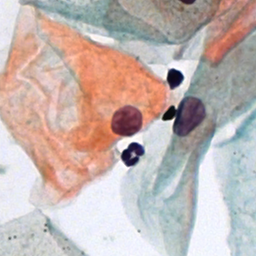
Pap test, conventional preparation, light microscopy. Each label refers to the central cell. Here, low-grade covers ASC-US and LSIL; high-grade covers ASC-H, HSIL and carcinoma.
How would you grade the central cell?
Seen here: negative (NILM).